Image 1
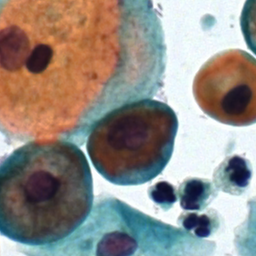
Papanicolaou-stained cervical smear at high power.
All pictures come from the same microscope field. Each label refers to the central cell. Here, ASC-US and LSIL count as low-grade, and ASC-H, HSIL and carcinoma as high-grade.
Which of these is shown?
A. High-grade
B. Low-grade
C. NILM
C. NILM
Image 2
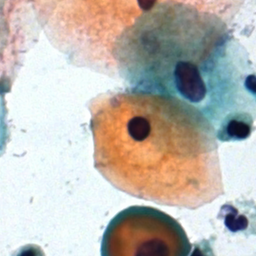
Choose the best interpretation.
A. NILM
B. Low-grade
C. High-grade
A. NILM
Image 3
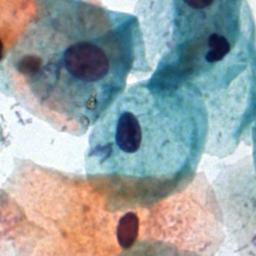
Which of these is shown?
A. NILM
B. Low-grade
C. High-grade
A. NILM